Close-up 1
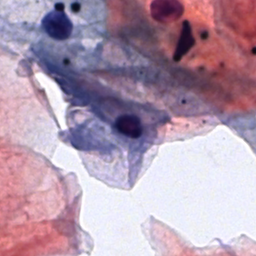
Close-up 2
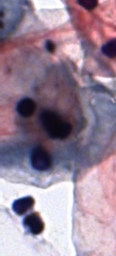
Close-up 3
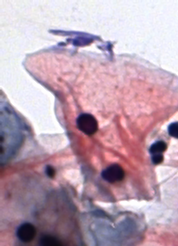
Papanicolaou-stained cervical smear at high power.
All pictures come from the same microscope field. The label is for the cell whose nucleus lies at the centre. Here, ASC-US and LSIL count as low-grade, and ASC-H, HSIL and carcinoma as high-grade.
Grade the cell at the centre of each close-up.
Close-up 1: negative for intraepithelial lesion or malignancy (NILM)
Close-up 2: negative for intraepithelial lesion or malignancy (NILM)
Close-up 3: negative for intraepithelial lesion or malignancy (NILM)